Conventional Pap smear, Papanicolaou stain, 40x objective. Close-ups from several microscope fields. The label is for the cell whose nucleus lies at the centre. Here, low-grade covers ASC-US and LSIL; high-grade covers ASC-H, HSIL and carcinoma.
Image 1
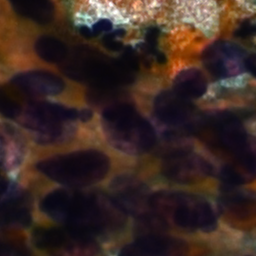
Interpretation: high-grade range, ASC-H to squamous cell carcinoma.
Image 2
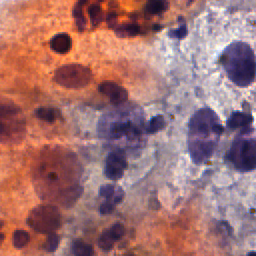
Seen here: low-grade.
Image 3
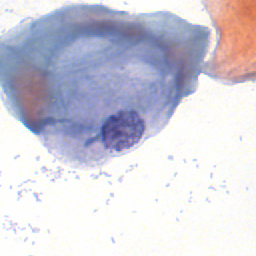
Low-grade.